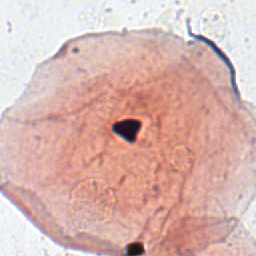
Conventional Pap smear, Papanicolaou stain, 40x objective.
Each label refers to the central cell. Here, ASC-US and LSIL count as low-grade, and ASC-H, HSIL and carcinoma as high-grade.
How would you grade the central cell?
Interpretation: negative for intraepithelial lesion or malignancy (NILM).